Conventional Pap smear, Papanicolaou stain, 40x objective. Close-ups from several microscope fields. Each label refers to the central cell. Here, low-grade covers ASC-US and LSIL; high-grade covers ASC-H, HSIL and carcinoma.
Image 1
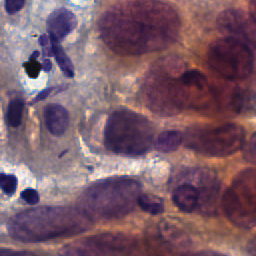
Classified as high-grade (ASC-H or worse).
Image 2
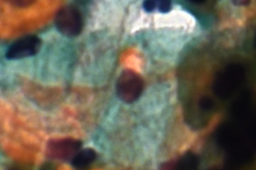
NILM.
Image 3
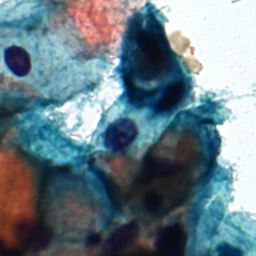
Seen here: NILM.
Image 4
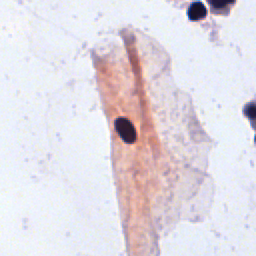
Seen here: NILM.
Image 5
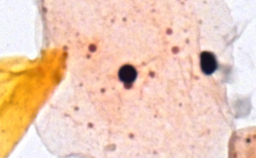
NILM.